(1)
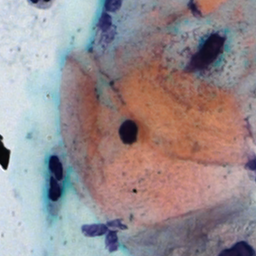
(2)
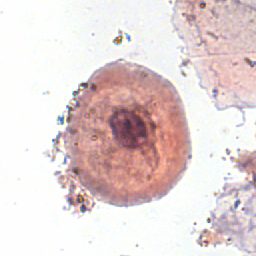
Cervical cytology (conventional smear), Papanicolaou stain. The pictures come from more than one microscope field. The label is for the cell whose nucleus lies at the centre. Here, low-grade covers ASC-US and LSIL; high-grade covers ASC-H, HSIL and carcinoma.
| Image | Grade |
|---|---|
| 1 | negative for intraepithelial lesion or malignancy (NILM) |
| 2 | negative for intraepithelial lesion or malignancy (NILM) |